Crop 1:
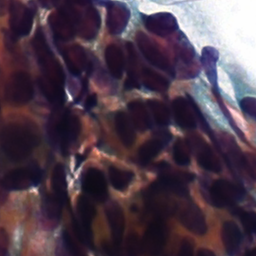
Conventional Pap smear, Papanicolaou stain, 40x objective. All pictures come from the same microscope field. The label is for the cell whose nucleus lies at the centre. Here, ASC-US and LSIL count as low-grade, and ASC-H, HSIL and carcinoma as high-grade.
Classified as high-grade (ASC-H or worse).
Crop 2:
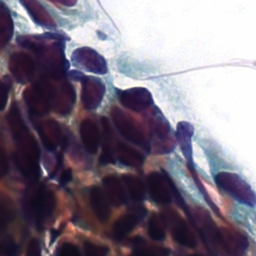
Interpretation: high-grade (ASC-H or worse).